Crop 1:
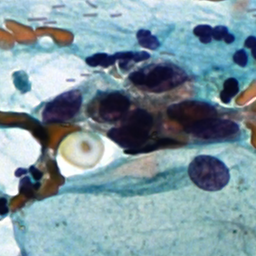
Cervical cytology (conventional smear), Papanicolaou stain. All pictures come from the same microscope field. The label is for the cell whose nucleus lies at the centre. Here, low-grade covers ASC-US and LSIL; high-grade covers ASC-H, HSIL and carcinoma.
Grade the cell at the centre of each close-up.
Seen here: high-grade range, ASC-H to squamous cell carcinoma.
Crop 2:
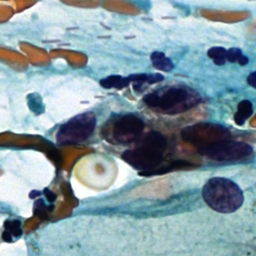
Read as high-grade range, ASC-H to squamous cell carcinoma.
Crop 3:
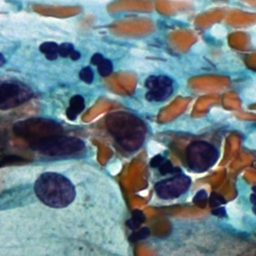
Seen here: high-grade range, ASC-H to squamous cell carcinoma.
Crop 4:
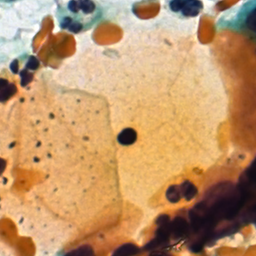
NILM.
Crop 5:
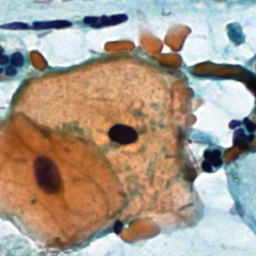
Classified as NILM.